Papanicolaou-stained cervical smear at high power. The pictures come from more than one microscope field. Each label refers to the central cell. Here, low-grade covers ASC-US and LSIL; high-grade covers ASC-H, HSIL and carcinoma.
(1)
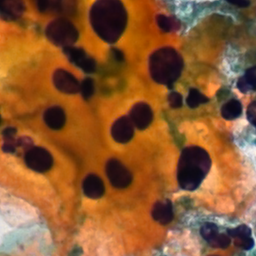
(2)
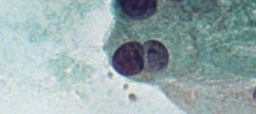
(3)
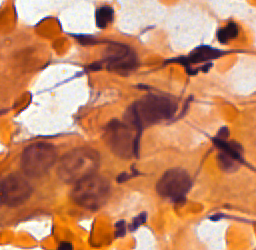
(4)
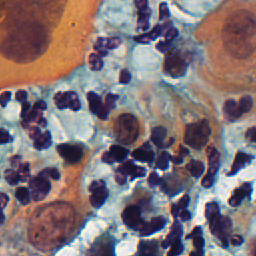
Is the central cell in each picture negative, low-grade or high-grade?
Image 1: low-grade (ASC-US or LSIL)
Image 2: low-grade (ASC-US or LSIL)
Image 3: negative (NILM)
Image 4: negative (NILM)